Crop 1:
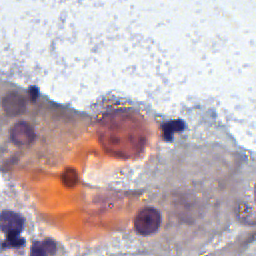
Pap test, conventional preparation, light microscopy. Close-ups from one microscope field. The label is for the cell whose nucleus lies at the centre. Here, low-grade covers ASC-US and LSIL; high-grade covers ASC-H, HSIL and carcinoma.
Grade: atypical or low-grade squamous change (ASC-US or LSIL)
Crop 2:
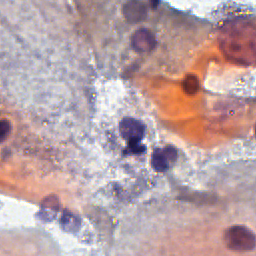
Grade: negative (NILM)